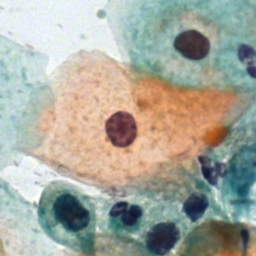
Pap test, conventional preparation, light microscopy.
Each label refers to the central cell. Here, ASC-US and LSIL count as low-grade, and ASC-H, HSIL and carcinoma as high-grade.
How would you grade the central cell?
Negative for intraepithelial lesion or malignancy (NILM).